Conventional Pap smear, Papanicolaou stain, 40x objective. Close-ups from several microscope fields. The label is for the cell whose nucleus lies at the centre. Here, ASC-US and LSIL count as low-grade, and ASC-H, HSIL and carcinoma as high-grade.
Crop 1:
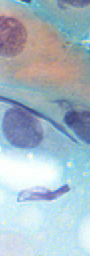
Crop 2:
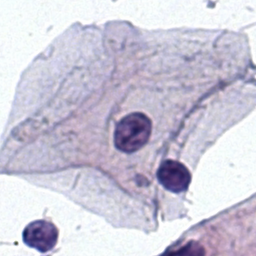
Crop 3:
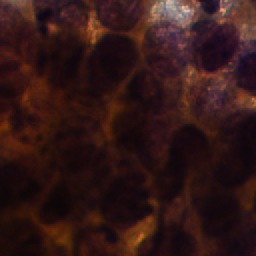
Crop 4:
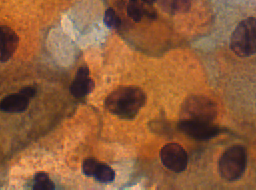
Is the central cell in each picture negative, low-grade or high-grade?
Crop 1: negative (NILM)
Crop 2: negative (NILM)
Crop 3: high-grade (ASC-H or worse)
Crop 4: negative (NILM)